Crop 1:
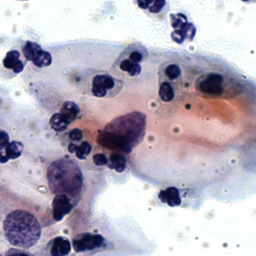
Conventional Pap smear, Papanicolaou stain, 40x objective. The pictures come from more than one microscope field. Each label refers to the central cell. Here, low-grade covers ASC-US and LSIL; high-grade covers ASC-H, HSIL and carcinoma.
Read as NILM.
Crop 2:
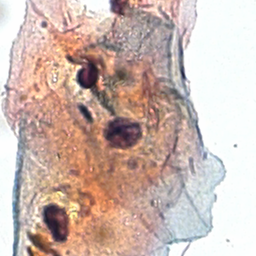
Read as NILM.
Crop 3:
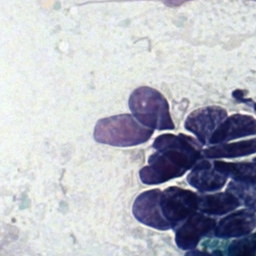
Seen here: high-grade squamous abnormality (ASC-H, HSIL or carcinoma).
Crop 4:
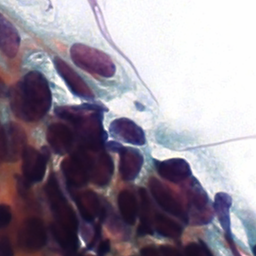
Seen here: high-grade squamous abnormality (ASC-H, HSIL or carcinoma).
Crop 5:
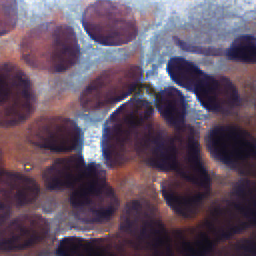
Seen here: high-grade squamous abnormality (ASC-H, HSIL or carcinoma).
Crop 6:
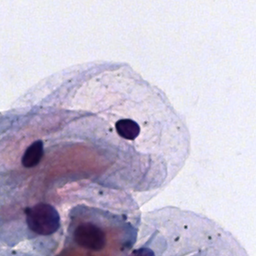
Interpretation: NILM.